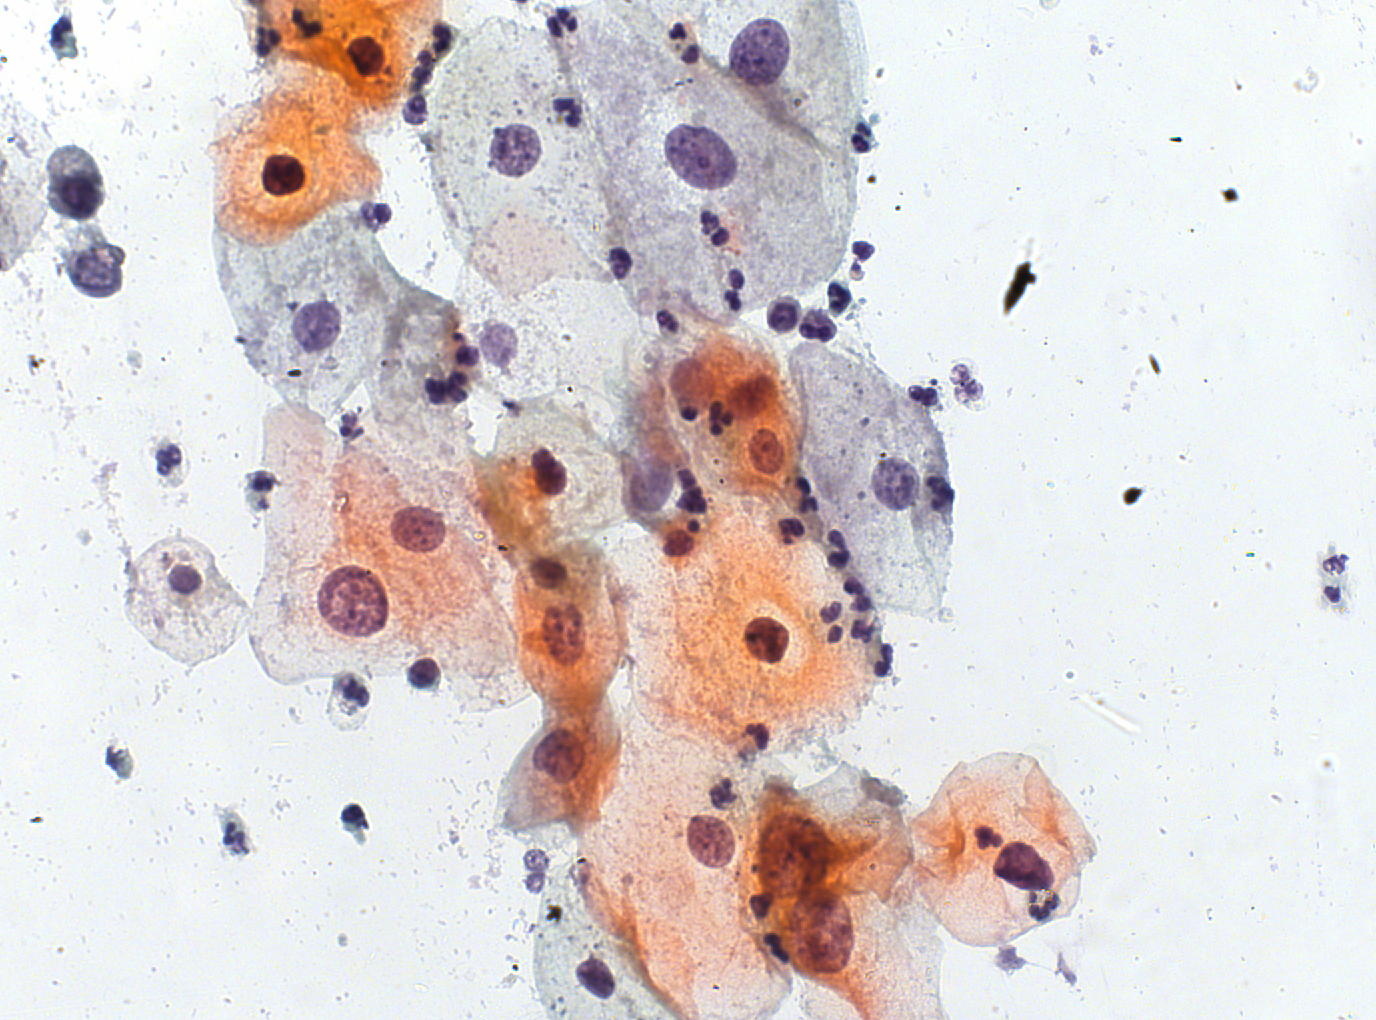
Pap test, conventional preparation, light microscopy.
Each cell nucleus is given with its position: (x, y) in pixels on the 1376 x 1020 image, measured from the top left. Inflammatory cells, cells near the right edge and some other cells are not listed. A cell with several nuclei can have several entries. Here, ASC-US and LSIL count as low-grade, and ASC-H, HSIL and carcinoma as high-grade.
- (763, 47): low-grade
- (359, 63): low-grade
- (513, 153): NILM
- (700, 153): low-grade
- (293, 169): low-grade
- (327, 323): NILM
- (505, 344): NILM
- (690, 385): NILM
- (772, 451): NILM
- (554, 474): NILM
- (915, 483): NILM
- (654, 491): NILM
- (432, 533): NILM
- (190, 576): NILM
- (354, 594): low-grade
- (568, 631): low-grade
- (773, 642): low-grade
- (560, 757): low-grade
- (709, 840): low-grade
- (787, 843): low-grade
- (1023, 863): low-grade
- (824, 935): low-grade
- (600, 970): NILM
Listed nuclei by grade: 12 low-grade and 11 NILM.
Highest grade among these cells: low-grade range, ASC-US to LSIL.